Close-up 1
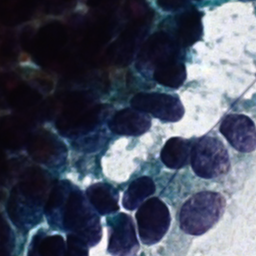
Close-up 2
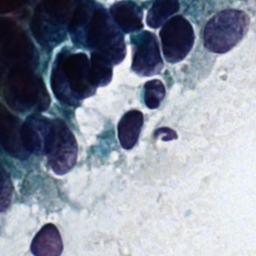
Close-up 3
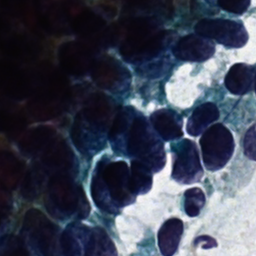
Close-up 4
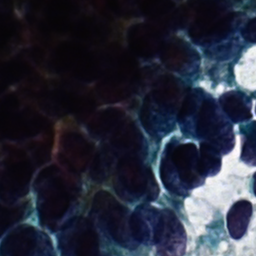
Conventional Pap smear, Papanicolaou stain, 40x objective.
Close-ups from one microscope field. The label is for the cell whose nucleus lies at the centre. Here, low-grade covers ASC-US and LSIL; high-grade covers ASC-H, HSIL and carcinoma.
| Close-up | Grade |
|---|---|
| 1 | high-grade |
| 2 | high-grade |
| 3 | high-grade |
| 4 | high-grade |